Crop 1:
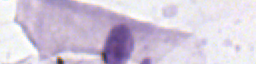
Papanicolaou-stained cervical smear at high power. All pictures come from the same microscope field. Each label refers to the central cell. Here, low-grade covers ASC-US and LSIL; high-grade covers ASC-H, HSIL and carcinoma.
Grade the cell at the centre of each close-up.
NILM.
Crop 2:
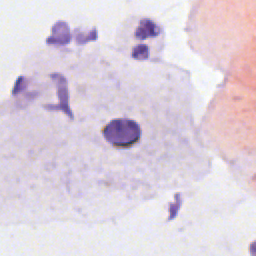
Interpretation: NILM.